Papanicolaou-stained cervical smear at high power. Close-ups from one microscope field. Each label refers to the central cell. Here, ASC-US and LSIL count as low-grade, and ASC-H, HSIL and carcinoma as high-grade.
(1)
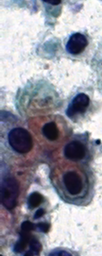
Classified as high-grade.
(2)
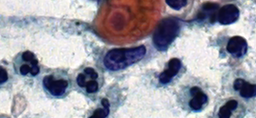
High-grade.
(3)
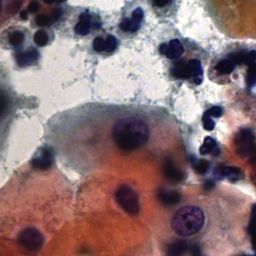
Low-grade (ASC-US or LSIL).
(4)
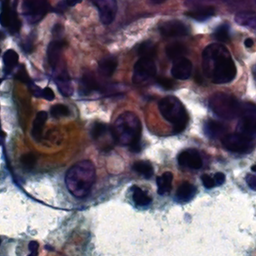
High-grade.
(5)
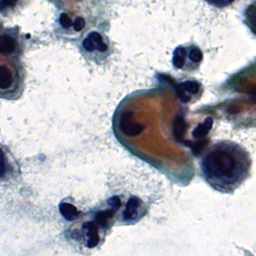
Interpretation: low-grade (ASC-US or LSIL).